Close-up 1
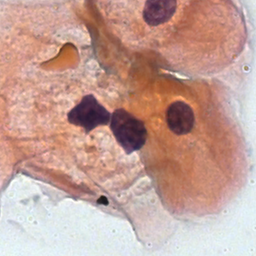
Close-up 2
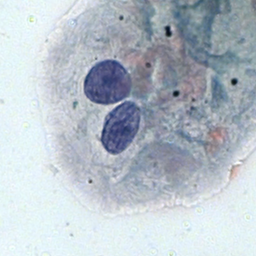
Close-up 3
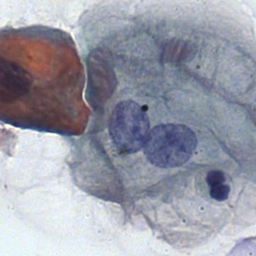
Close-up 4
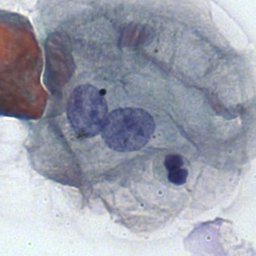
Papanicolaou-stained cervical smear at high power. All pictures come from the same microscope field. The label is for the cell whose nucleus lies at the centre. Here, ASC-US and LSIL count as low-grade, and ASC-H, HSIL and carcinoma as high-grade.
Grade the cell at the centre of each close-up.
Close-up 1: low-grade (ASC-US or LSIL)
Close-up 2: low-grade (ASC-US or LSIL)
Close-up 3: low-grade (ASC-US or LSIL)
Close-up 4: low-grade (ASC-US or LSIL)